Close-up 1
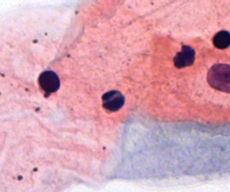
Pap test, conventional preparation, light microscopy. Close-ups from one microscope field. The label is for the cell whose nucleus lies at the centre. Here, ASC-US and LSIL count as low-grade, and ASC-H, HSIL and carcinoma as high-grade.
{"grade": "NILM"}
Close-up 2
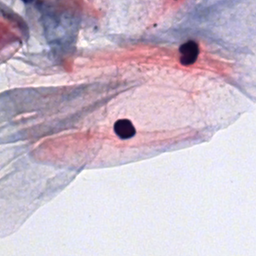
{"grade": "NILM"}
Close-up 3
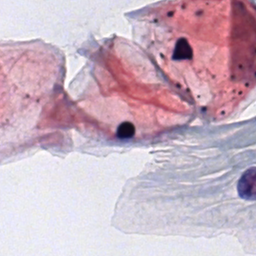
{"grade": "NILM"}
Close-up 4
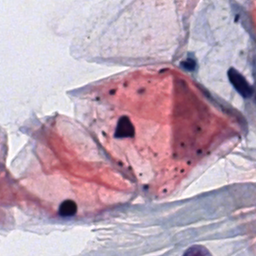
{"grade": "NILM"}